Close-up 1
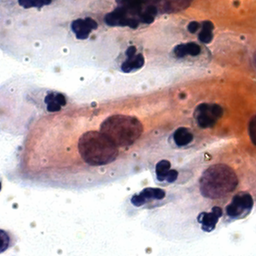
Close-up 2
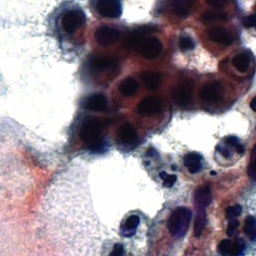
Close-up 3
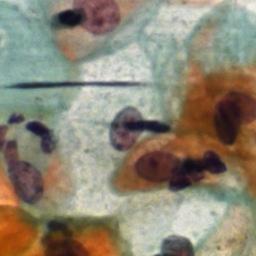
Conventional Pap smear, Papanicolaou stain, 40x objective.
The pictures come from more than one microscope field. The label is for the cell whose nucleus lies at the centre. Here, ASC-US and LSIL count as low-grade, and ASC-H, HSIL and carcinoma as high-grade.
Close-up 1: low-grade
Close-up 2: high-grade range, ASC-H to squamous cell carcinoma
Close-up 3: negative for intraepithelial lesion or malignancy (NILM)